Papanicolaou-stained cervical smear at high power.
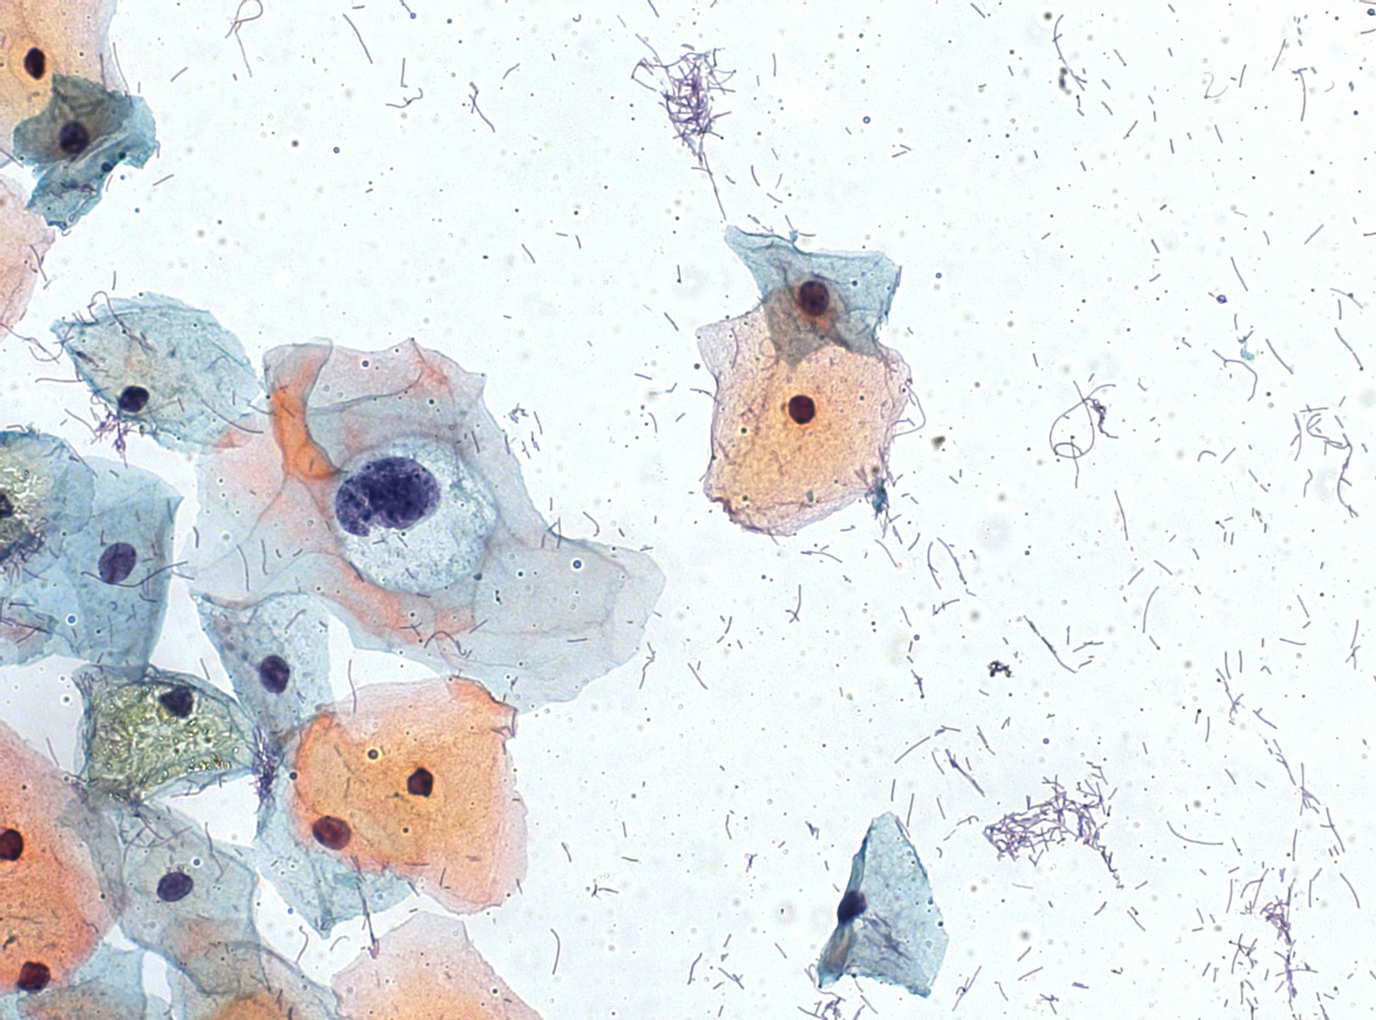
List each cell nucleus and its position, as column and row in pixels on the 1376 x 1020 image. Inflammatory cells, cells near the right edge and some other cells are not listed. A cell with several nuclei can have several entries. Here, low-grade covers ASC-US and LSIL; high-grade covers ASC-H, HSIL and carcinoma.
Low-grade: column 398, row 487; column 356, row 499
Negative for intraepithelial lesion or malignancy (NILM): column 35, row 62; column 73, row 140; column 813, row 297; column 131, row 398; column 801, row 409; column 115, row 563; column 272, row 672; column 176, row 699; column 424, row 783; column 331, row 830; column 9, row 842; column 176, row 886; column 851, row 908; column 32, row 977
Listed nuclei by grade: 14 NILM and 2 low-grade.
Highest grade among these cells: low-grade (ASC-US or LSIL).